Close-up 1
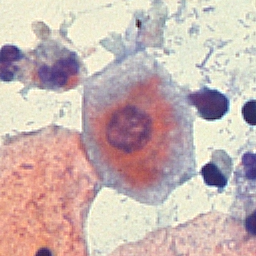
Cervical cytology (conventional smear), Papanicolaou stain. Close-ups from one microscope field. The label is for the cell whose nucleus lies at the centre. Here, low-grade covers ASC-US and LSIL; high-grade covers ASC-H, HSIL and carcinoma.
Read as high-grade.
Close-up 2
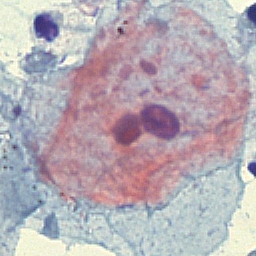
Read as NILM.